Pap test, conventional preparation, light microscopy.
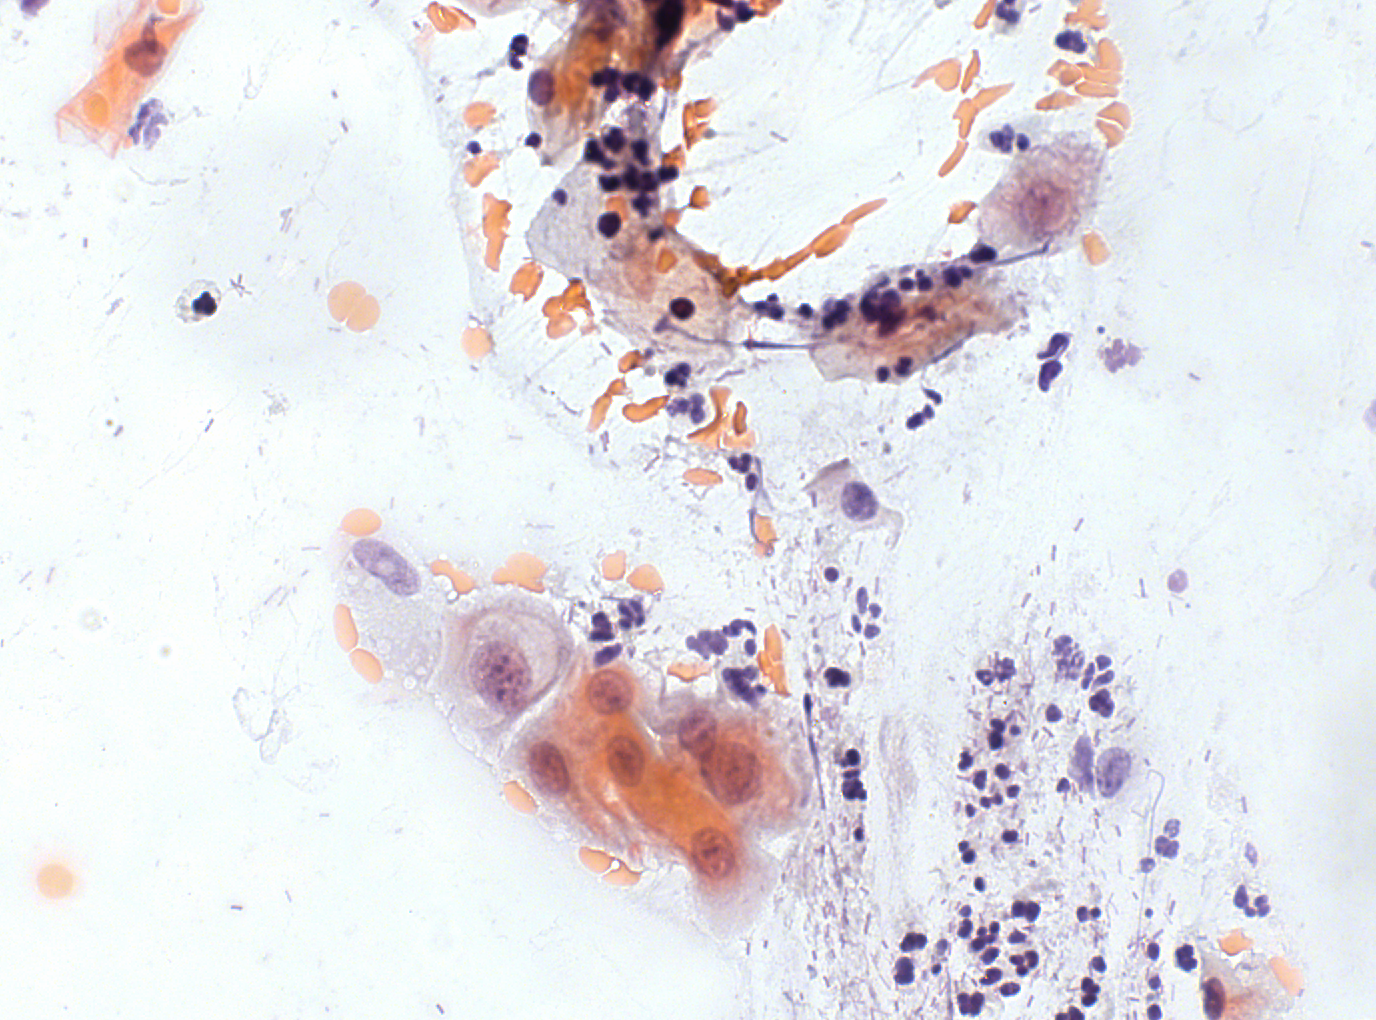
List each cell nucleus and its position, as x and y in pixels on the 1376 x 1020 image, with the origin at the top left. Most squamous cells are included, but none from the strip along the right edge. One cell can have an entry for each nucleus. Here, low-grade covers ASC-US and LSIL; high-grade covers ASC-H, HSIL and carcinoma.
Atypical or low-grade squamous change (ASC-US or LSIL): x=1046, y=203; x=384, y=561; x=501, y=675; x=698, y=728; x=728, y=767
NILM: x=144, y=67; x=539, y=89; x=614, y=224; x=687, y=302; x=891, y=317; x=861, y=498; x=608, y=688; x=615, y=760; x=552, y=769; x=1119, y=774; x=716, y=856; x=1214, y=1003
Highest grade among these cells: low-grade range, ASC-US to LSIL.